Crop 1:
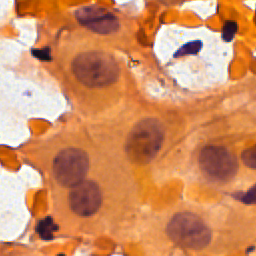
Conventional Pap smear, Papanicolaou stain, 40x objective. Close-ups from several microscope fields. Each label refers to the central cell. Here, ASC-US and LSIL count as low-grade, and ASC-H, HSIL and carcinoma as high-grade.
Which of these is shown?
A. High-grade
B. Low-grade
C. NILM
C. NILM
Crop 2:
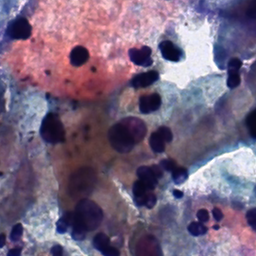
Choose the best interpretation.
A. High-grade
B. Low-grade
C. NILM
C. NILM